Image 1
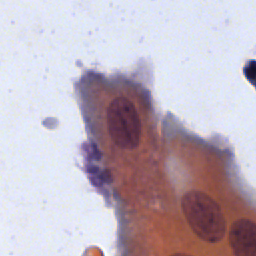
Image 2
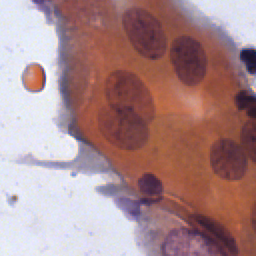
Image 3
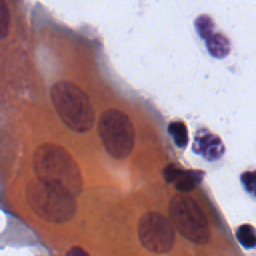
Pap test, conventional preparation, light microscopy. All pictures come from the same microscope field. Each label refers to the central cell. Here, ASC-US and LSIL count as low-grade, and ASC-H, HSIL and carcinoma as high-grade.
Image 1: low-grade
Image 2: low-grade
Image 3: low-grade